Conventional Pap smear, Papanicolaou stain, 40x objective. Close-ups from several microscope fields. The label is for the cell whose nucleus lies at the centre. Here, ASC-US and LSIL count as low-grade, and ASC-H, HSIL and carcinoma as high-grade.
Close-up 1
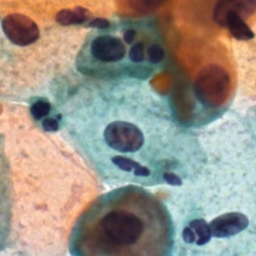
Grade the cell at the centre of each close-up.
Read as negative (NILM).
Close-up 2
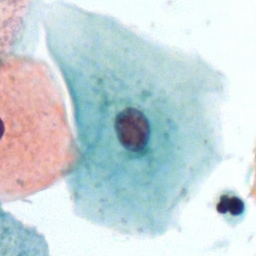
Interpretation: negative (NILM).
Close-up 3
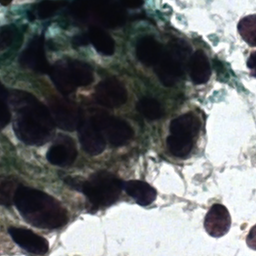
Classified as high-grade (ASC-H or worse).
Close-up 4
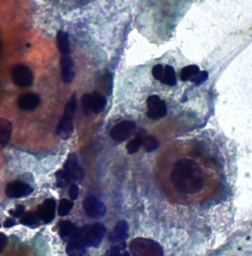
Interpretation: negative (NILM).
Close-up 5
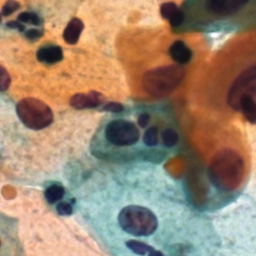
Interpretation: negative (NILM).